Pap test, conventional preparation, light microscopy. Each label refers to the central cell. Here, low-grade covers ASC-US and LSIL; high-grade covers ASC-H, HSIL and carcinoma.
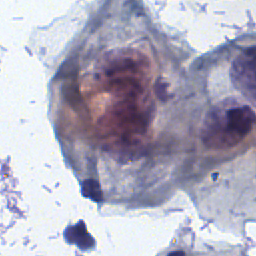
Low-grade.